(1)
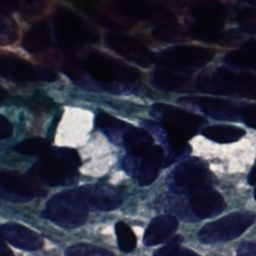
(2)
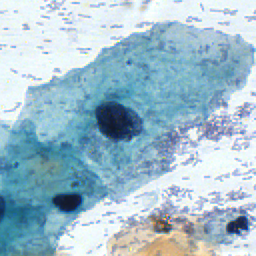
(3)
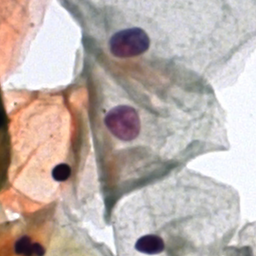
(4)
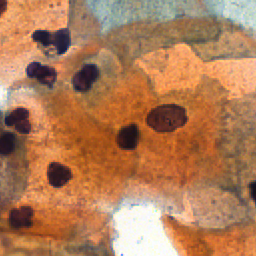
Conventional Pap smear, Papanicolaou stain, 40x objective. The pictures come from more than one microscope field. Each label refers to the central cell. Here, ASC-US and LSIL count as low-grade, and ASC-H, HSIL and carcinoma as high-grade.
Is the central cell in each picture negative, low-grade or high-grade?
Image 1: high-grade
Image 2: negative for intraepithelial lesion or malignancy (NILM)
Image 3: negative for intraepithelial lesion or malignancy (NILM)
Image 4: negative for intraepithelial lesion or malignancy (NILM)